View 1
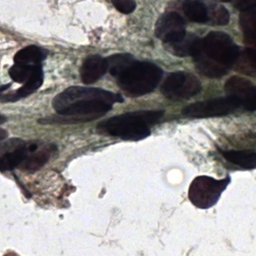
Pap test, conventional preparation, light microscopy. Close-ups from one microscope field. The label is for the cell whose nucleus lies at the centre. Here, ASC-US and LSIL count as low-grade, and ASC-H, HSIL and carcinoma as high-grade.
Grade: high-grade squamous abnormality (ASC-H, HSIL or carcinoma)
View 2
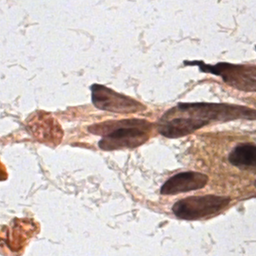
Grade: high-grade squamous abnormality (ASC-H, HSIL or carcinoma)
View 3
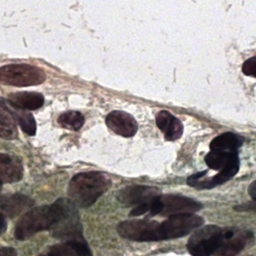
Grade: high-grade squamous abnormality (ASC-H, HSIL or carcinoma)
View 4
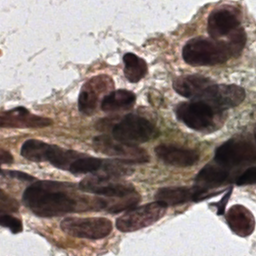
Grade: high-grade squamous abnormality (ASC-H, HSIL or carcinoma)
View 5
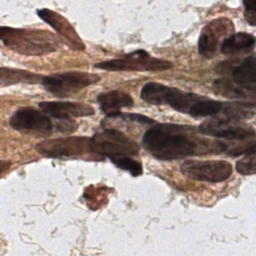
Grade: high-grade squamous abnormality (ASC-H, HSIL or carcinoma)
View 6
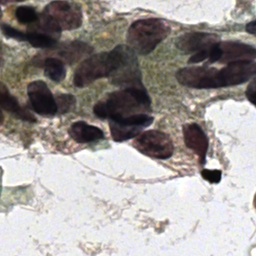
Grade: high-grade squamous abnormality (ASC-H, HSIL or carcinoma)